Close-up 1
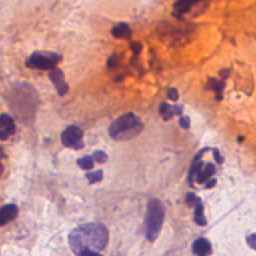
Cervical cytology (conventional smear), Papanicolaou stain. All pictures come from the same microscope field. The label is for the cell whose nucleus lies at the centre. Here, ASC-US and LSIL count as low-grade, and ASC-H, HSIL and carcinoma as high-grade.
Classified as negative for intraepithelial lesion or malignancy (NILM).
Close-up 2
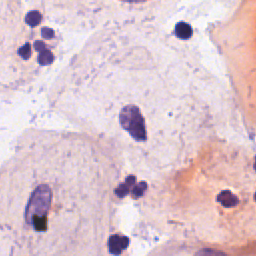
Seen here: negative for intraepithelial lesion or malignancy (NILM).
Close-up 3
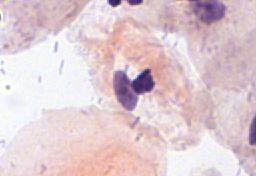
Classified as negative for intraepithelial lesion or malignancy (NILM).
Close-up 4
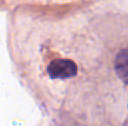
Seen here: negative for intraepithelial lesion or malignancy (NILM).
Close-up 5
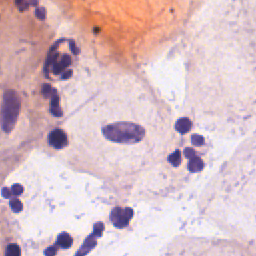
Negative for intraepithelial lesion or malignancy (NILM).